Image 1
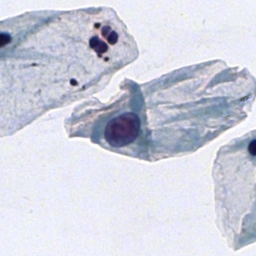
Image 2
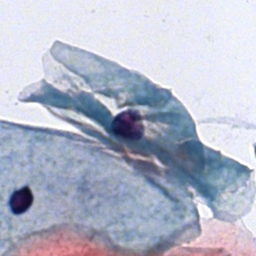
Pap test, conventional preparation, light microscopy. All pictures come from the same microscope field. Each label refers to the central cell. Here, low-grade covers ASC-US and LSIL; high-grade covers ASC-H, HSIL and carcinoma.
Image 1: NILM
Image 2: NILM